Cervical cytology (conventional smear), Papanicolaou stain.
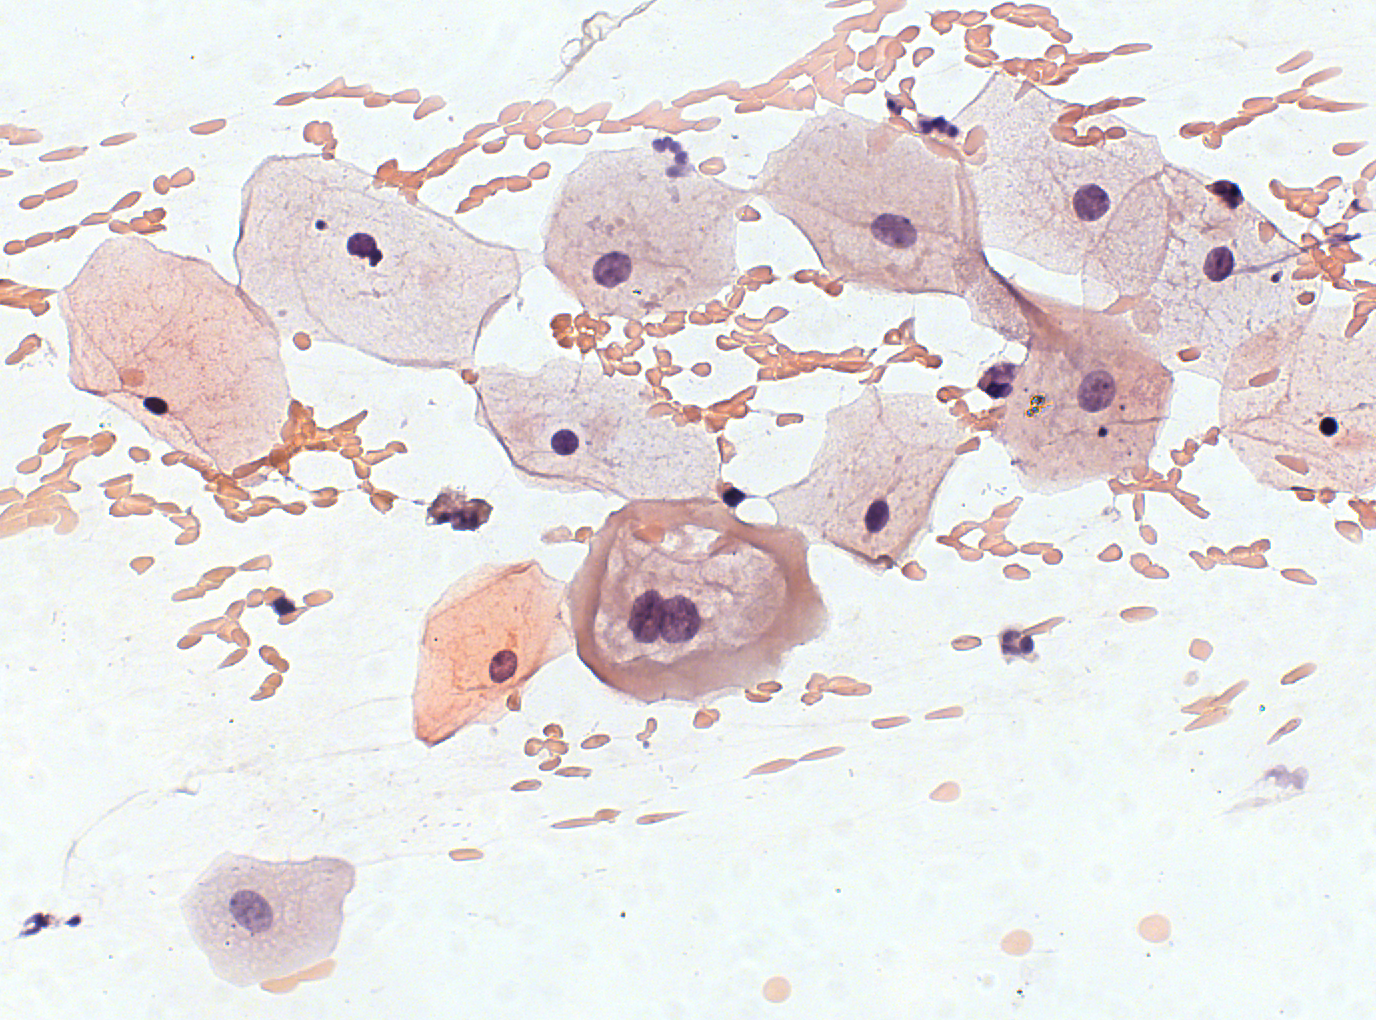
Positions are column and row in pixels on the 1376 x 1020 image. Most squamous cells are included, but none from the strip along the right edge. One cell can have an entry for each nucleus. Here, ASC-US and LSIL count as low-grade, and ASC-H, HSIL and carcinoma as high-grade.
NILM at column 1100, row 200
NILM at column 886, row 228
NILM at column 369, row 242
NILM at column 1222, row 258
NILM at column 606, row 275
NILM at column 1096, row 387
NILM at column 158, row 404
NILM at column 566, row 438
NILM at column 883, row 521
Low-grade at column 651, row 616
Low-grade at column 682, row 622
NILM at column 503, row 652
NILM at column 257, row 907
Highest grade among these cells: atypical or low-grade squamous change (ASC-US or LSIL).